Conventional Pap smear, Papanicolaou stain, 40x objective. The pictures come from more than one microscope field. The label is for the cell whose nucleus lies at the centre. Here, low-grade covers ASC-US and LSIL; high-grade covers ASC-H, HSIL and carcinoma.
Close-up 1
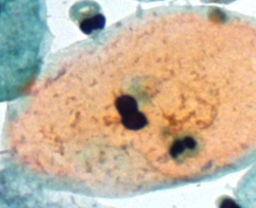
Classified as NILM.
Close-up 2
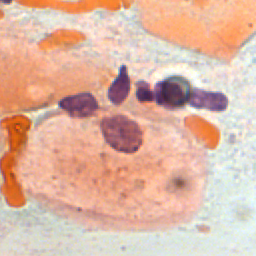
Read as NILM.
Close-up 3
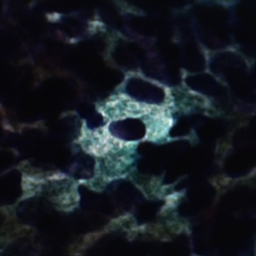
Interpretation: high-grade (ASC-H or worse).